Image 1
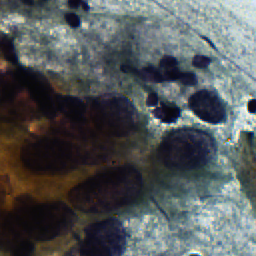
Cervical cytology (conventional smear), Papanicolaou stain.
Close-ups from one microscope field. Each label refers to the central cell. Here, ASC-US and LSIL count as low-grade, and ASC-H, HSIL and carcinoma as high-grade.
Seen here: high-grade (ASC-H or worse).
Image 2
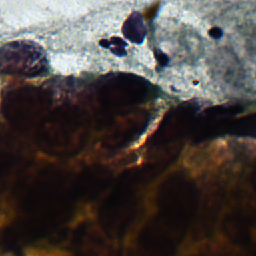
Read as high-grade (ASC-H or worse).
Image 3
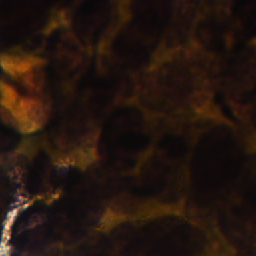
Read as high-grade (ASC-H or worse).
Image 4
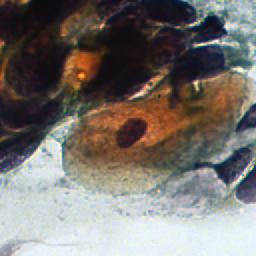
Read as negative for intraepithelial lesion or malignancy (NILM).